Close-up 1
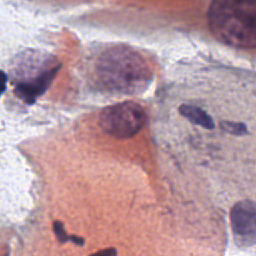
Papanicolaou-stained cervical smear at high power.
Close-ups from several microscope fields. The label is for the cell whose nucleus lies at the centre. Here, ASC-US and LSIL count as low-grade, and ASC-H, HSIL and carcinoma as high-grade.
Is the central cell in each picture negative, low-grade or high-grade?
Seen here: atypical or low-grade squamous change (ASC-US or LSIL).
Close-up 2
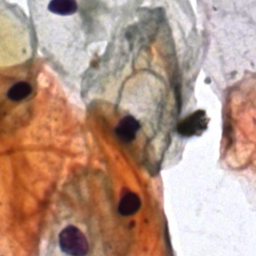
Seen here: negative for intraepithelial lesion or malignancy (NILM).
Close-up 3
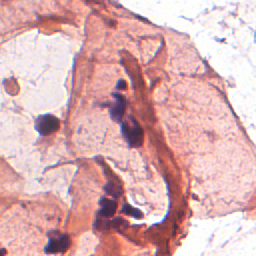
Interpretation: negative for intraepithelial lesion or malignancy (NILM).
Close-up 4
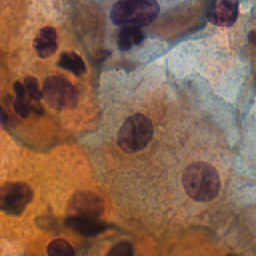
Interpretation: negative for intraepithelial lesion or malignancy (NILM).